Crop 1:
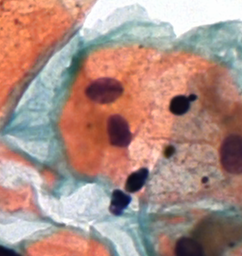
Cervical cytology (conventional smear), Papanicolaou stain.
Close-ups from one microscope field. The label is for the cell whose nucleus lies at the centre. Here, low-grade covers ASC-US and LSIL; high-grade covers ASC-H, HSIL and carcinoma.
Negative for intraepithelial lesion or malignancy (NILM).
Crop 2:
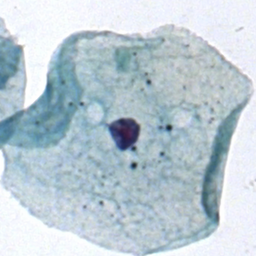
Seen here: negative for intraepithelial lesion or malignancy (NILM).
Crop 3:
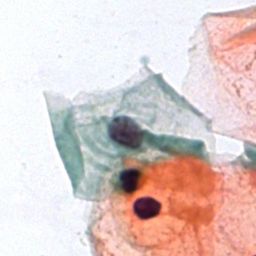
Interpretation: negative for intraepithelial lesion or malignancy (NILM).
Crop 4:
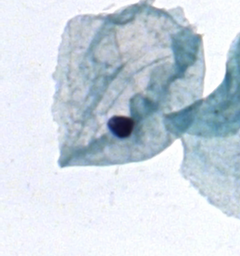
Negative for intraepithelial lesion or malignancy (NILM).
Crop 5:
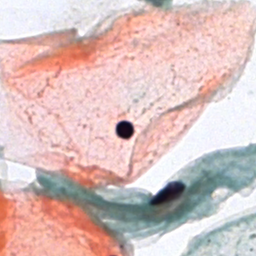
Negative for intraepithelial lesion or malignancy (NILM).
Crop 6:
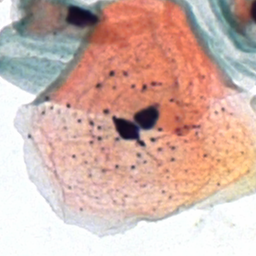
Interpretation: negative for intraepithelial lesion or malignancy (NILM).
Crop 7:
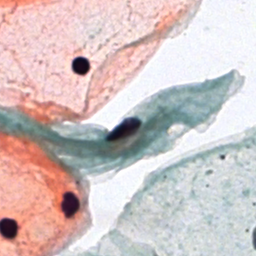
Seen here: negative for intraepithelial lesion or malignancy (NILM).
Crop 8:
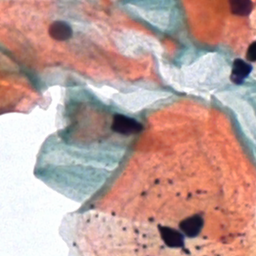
Interpretation: negative for intraepithelial lesion or malignancy (NILM).